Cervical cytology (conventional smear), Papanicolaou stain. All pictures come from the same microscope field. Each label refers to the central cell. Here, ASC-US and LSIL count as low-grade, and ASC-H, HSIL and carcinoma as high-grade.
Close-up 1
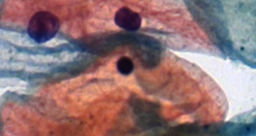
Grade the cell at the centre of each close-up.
Classified as negative for intraepithelial lesion or malignancy (NILM).
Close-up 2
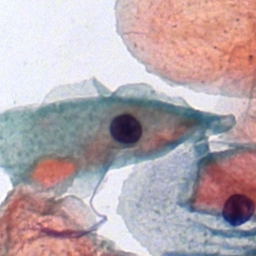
Interpretation: negative for intraepithelial lesion or malignancy (NILM).
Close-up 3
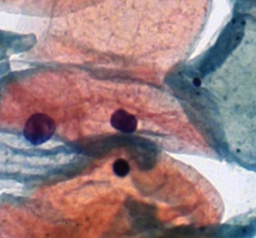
Classified as negative for intraepithelial lesion or malignancy (NILM).
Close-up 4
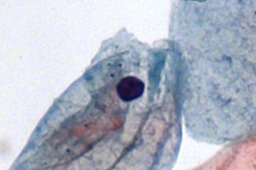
Negative for intraepithelial lesion or malignancy (NILM).
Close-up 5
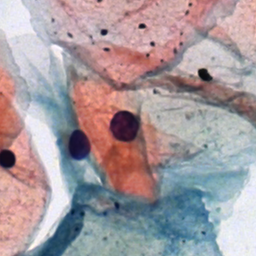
Negative for intraepithelial lesion or malignancy (NILM).
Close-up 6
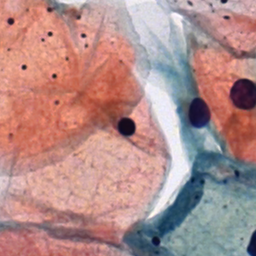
Negative for intraepithelial lesion or malignancy (NILM).
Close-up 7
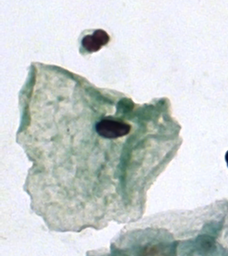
Seen here: negative for intraepithelial lesion or malignancy (NILM).
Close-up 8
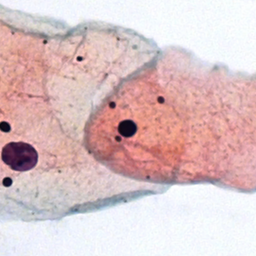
Classified as negative for intraepithelial lesion or malignancy (NILM).